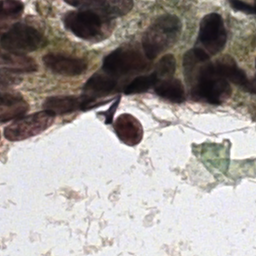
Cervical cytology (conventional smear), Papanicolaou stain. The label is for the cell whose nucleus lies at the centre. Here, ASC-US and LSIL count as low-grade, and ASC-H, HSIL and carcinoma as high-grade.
{"grade": "high-grade"}